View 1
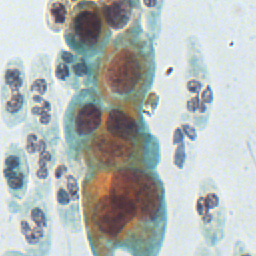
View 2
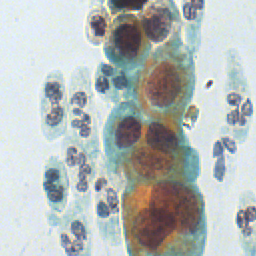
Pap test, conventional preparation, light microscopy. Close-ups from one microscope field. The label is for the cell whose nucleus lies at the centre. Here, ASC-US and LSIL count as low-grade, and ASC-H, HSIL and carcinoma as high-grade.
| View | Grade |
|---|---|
| 1 | high-grade |
| 2 | high-grade |